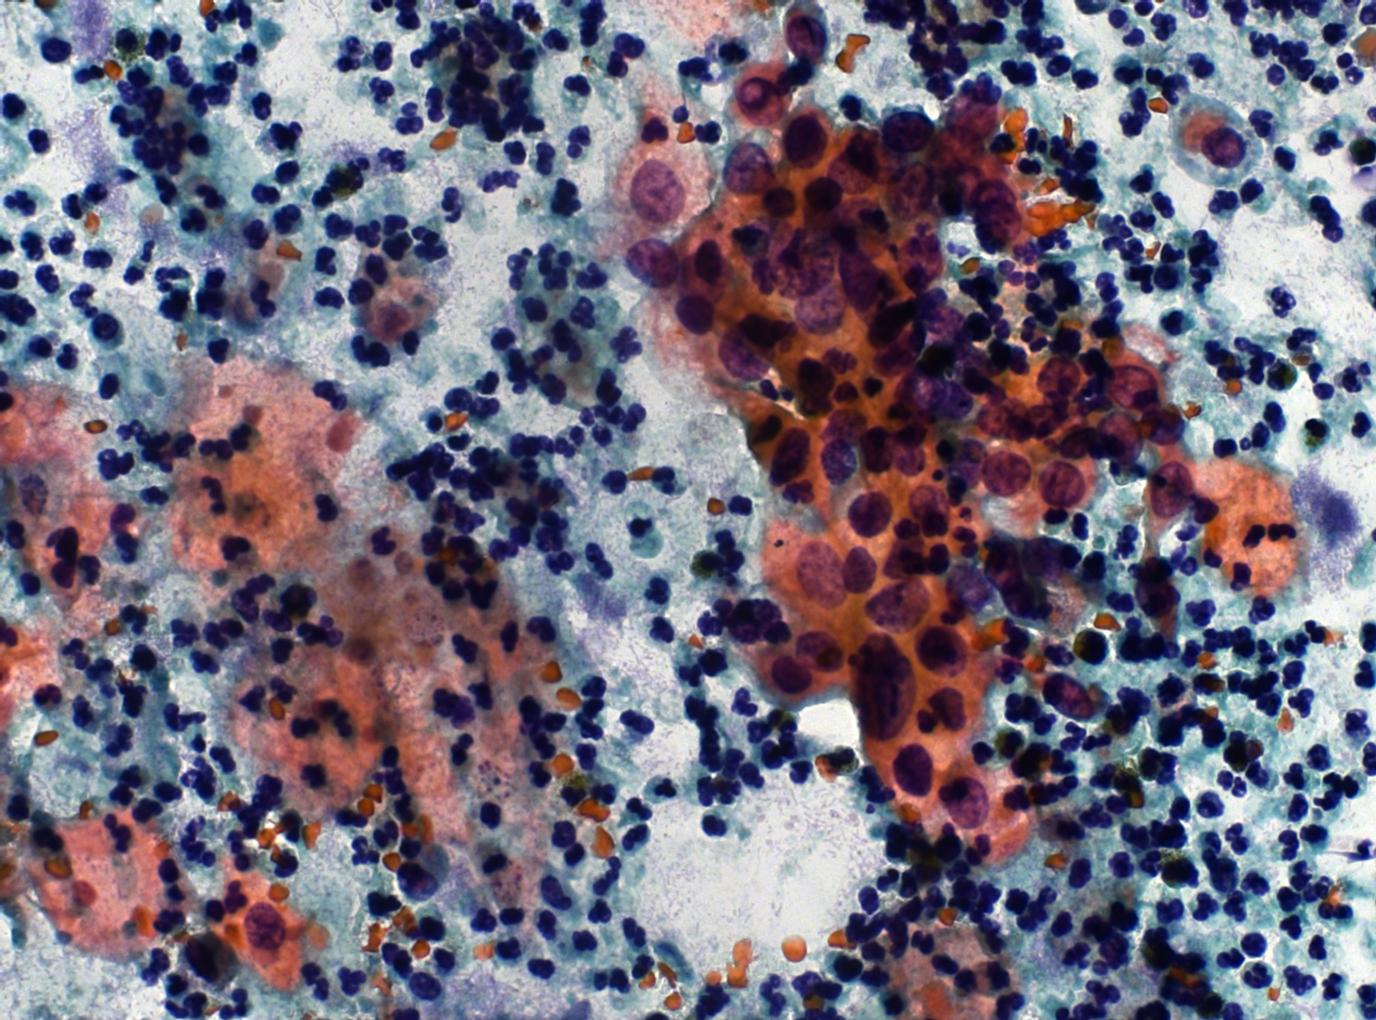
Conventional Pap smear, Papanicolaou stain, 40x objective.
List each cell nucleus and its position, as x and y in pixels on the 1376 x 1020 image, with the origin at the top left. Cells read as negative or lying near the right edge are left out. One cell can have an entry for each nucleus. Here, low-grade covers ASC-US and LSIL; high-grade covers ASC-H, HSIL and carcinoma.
High-grade at x=811, y=34
High-grade at x=761, y=99
High-grade at x=963, y=113
High-grade at x=807, y=134
High-grade at x=905, y=138
High-grade at x=744, y=161
High-grade at x=855, y=161
High-grade at x=648, y=176
High-grade at x=965, y=182
High-grade at x=905, y=189
High-grade at x=819, y=192
High-grade at x=989, y=224
High-grade at x=809, y=257
High-grade at x=657, y=260
High-grade at x=816, y=311
High-grade at x=693, y=317
High-grade at x=752, y=354
High-grade at x=1062, y=370
High-grade at x=816, y=381
High-grade at x=1134, y=388
High-grade at x=1044, y=409
High-grade at x=1002, y=416
High-grade at x=767, y=432
High-grade at x=1118, y=440
High-grade at x=879, y=450
High-grade at x=836, y=452
High-grade at x=786, y=453
High-grade at x=914, y=453
High-grade at x=977, y=461
High-grade at x=1001, y=473
High-grade at x=1172, y=478
High-grade at x=1059, y=490
High-grade at x=942, y=503
High-grade at x=864, y=509
High-grade at x=1044, y=561
High-grade at x=1008, y=562
High-grade at x=863, y=569
High-grade at x=819, y=571
High-grade at x=972, y=587
High-grade at x=1158, y=594
High-grade at x=1023, y=597
High-grade at x=903, y=599
High-grade at x=819, y=647
High-grade at x=948, y=647
High-grade at x=788, y=673
High-grade at x=897, y=683
High-grade at x=1071, y=695
High-grade at x=908, y=761
High-grade at x=971, y=799
Highest grade among these cells: high-grade squamous abnormality (ASC-H, HSIL or carcinoma).